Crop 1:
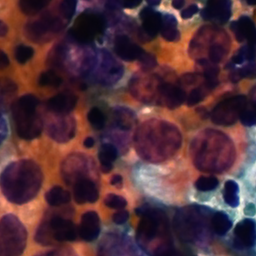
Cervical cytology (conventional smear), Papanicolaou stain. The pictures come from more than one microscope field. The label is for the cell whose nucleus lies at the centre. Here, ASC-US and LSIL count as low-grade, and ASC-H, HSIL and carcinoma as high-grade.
Seen here: high-grade.
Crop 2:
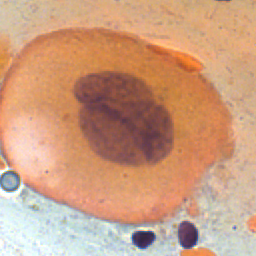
Read as low-grade (ASC-US or LSIL).
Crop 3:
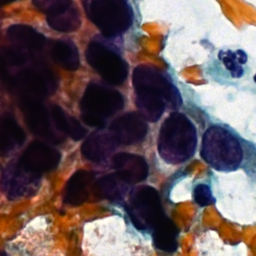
Classified as high-grade.